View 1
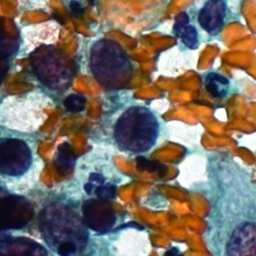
Papanicolaou-stained cervical smear at high power.
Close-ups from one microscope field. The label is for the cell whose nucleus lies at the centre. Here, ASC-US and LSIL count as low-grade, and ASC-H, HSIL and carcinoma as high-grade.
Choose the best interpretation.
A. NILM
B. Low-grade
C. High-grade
C. High-grade
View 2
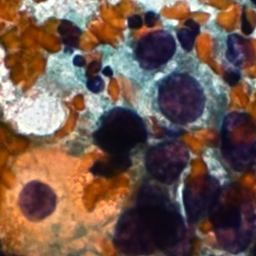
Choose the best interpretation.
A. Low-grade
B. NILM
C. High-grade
C. High-grade
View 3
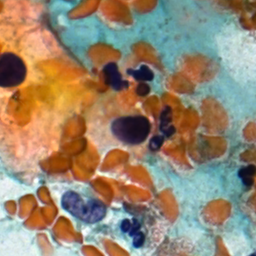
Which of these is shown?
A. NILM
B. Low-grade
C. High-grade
A. NILM